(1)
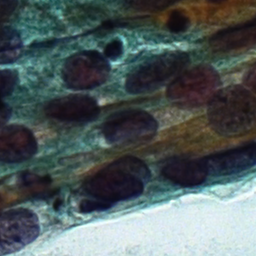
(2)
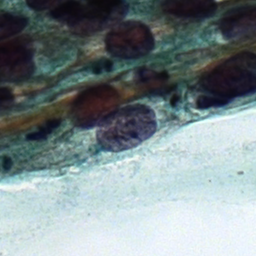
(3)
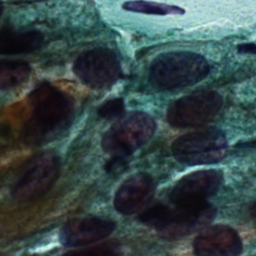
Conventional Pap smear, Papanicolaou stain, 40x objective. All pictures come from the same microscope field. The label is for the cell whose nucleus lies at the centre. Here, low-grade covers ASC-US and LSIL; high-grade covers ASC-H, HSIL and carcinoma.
Image 1: high-grade squamous abnormality (ASC-H, HSIL or carcinoma)
Image 2: high-grade squamous abnormality (ASC-H, HSIL or carcinoma)
Image 3: high-grade squamous abnormality (ASC-H, HSIL or carcinoma)